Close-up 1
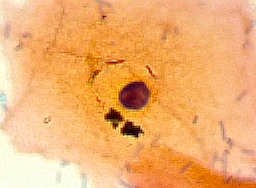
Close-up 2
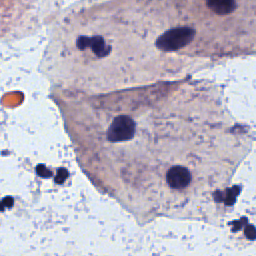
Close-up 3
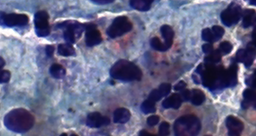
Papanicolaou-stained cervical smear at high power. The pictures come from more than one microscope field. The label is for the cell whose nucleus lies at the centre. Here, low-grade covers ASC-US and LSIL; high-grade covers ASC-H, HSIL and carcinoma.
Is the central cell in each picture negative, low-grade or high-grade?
Close-up 1: negative for intraepithelial lesion or malignancy (NILM)
Close-up 2: negative for intraepithelial lesion or malignancy (NILM)
Close-up 3: negative for intraepithelial lesion or malignancy (NILM)